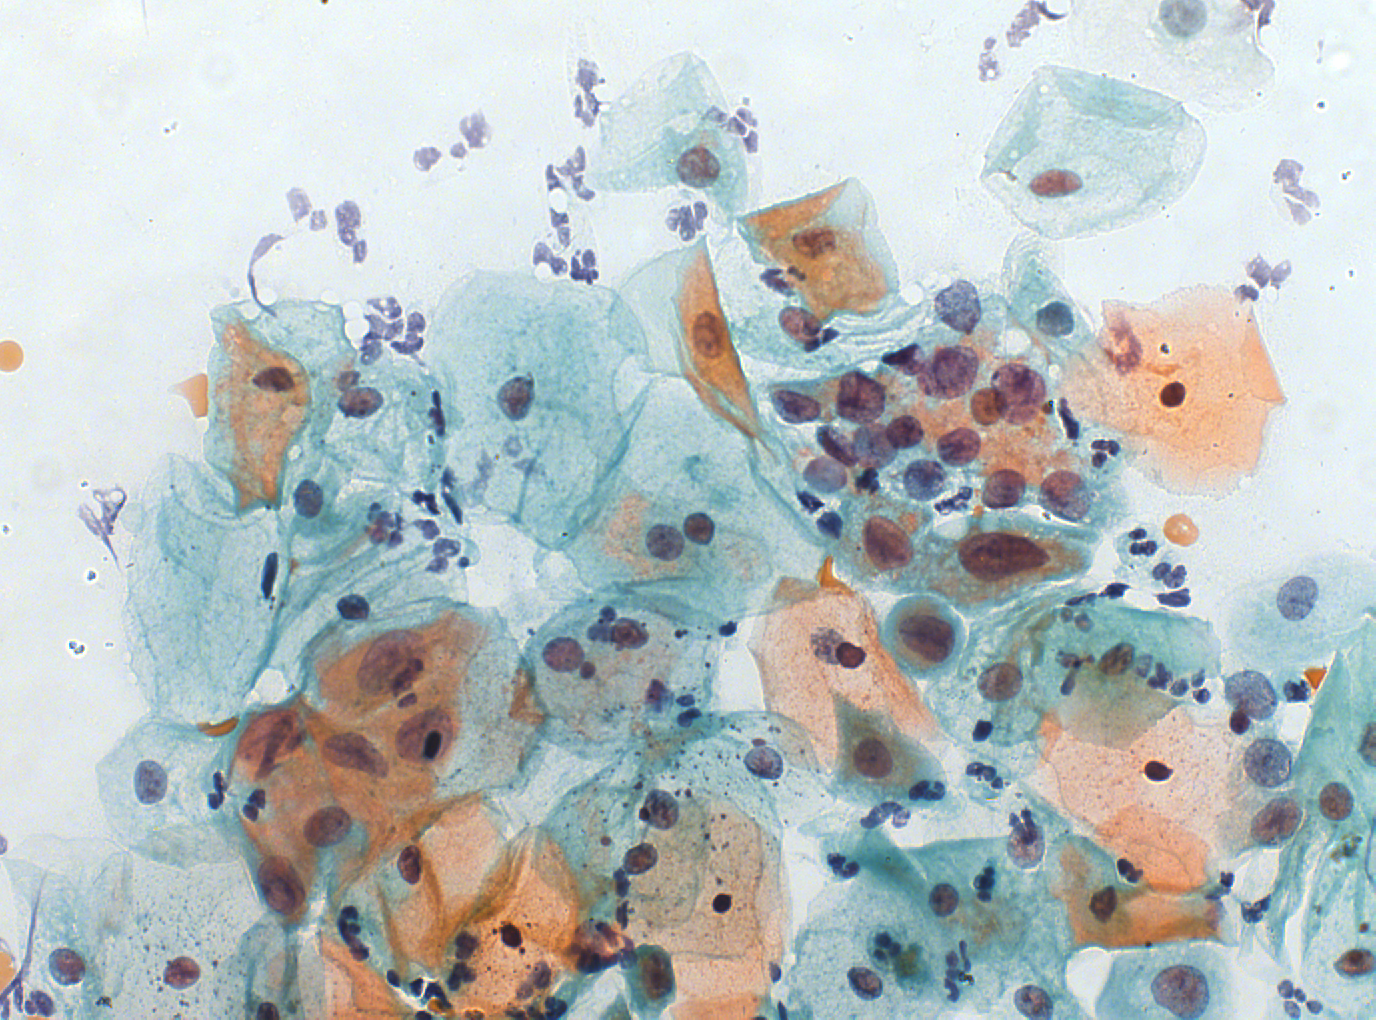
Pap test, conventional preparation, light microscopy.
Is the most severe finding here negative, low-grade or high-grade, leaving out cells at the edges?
High-grade squamous abnormality (ASC-H, HSIL or carcinoma).
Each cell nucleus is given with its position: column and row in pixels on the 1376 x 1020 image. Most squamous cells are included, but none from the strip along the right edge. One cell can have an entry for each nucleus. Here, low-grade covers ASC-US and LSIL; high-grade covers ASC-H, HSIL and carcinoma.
- column 1180, row 20: NILM
- column 704, row 169: NILM
- column 1057, row 183: NILM
- column 818, row 242: NILM
- column 962, row 303: high-grade
- column 1050, row 322: NILM
- column 795, row 328: NILM
- column 710, row 333: NILM
- column 274, row 375: NILM
- column 953, row 377: high-grade
- column 1022, row 393: high-grade
- column 509, row 394: NILM
- column 1173, row 395: NILM
- column 364, row 399: NILM
- column 855, row 400: high-grade
- column 795, row 405: high-grade
- column 900, row 425: high-grade
- column 838, row 442: high-grade
- column 879, row 443: high-grade
- column 957, row 445: high-grade
- column 829, row 472: high-grade
- column 924, row 479: high-grade
- column 1008, row 488: high-grade
- column 1074, row 488: high-grade
- column 304, row 490: NILM
- column 694, row 527: NILM
- column 662, row 533: NILM
- column 888, row 544: high-grade
- column 1002, row 554: high-grade
- column 272, row 568: NILM
- column 354, row 604: NILM
- column 635, row 630: NILM
- column 928, row 633: high-grade
- column 832, row 641: NILM
- column 563, row 650: NILM
- column 1122, row 655: NILM
- column 388, row 660: low-grade
- column 998, row 685: NILM
- column 1255, row 695: low-grade
- column 265, row 734: low-grade
- column 429, row 737: low-grade
- column 870, row 750: NILM
- column 353, row 752: low-grade
- column 1268, row 761: low-grade
- column 762, row 764: NILM
- column 149, row 771: NILM
- column 1158, row 772: NILM
- column 650, row 805: NILM
- column 1020, row 849: NILM
- column 637, row 858: NILM
- column 412, row 859: NILM
- column 283, row 876: low-grade
- column 944, row 897: NILM
- column 1103, row 902: NILM
- column 724, row 912: NILM
- column 517, row 935: NILM
- column 58, row 956: NILM
- column 177, row 973: NILM
- column 659, row 976: high-grade
- column 1182, row 987: low-grade
- column 870, row 988: NILM
- column 1035, row 1000: NILM
Listed nuclei by grade: 37 NILM, 17 high-grade and 8 low-grade.